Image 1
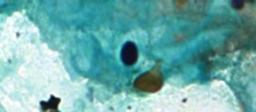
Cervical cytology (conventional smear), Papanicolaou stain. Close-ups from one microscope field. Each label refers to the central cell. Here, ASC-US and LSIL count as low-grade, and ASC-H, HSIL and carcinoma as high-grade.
{"grade": "NILM"}
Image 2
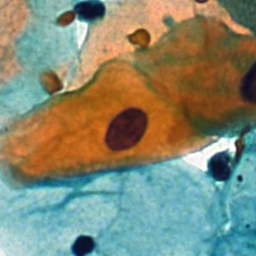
{"grade": "low-grade"}
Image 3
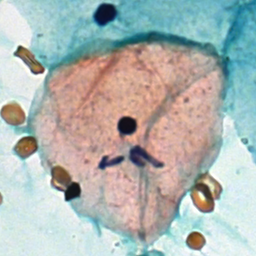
{"grade": "NILM"}
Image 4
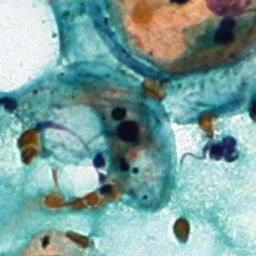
{"grade": "NILM"}